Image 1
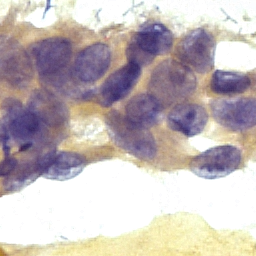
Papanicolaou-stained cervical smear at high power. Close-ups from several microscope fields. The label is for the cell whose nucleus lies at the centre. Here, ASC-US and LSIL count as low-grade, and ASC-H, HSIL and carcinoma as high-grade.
Grade: NILM
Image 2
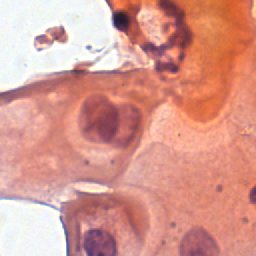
Grade: low-grade
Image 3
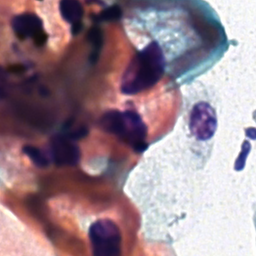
Grade: low-grade
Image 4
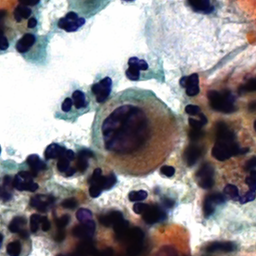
Grade: high-grade
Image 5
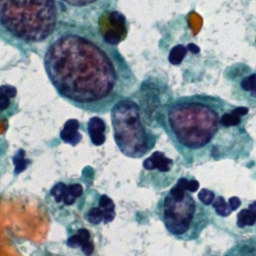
Grade: high-grade
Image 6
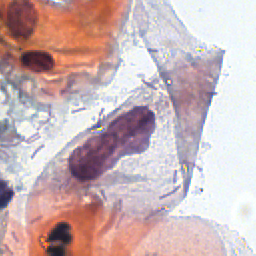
Grade: low-grade
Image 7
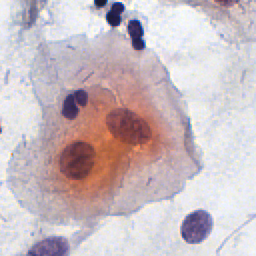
Grade: NILM
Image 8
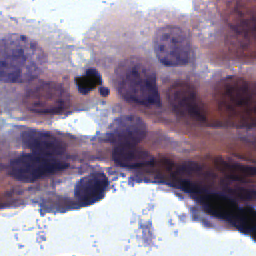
Grade: high-grade